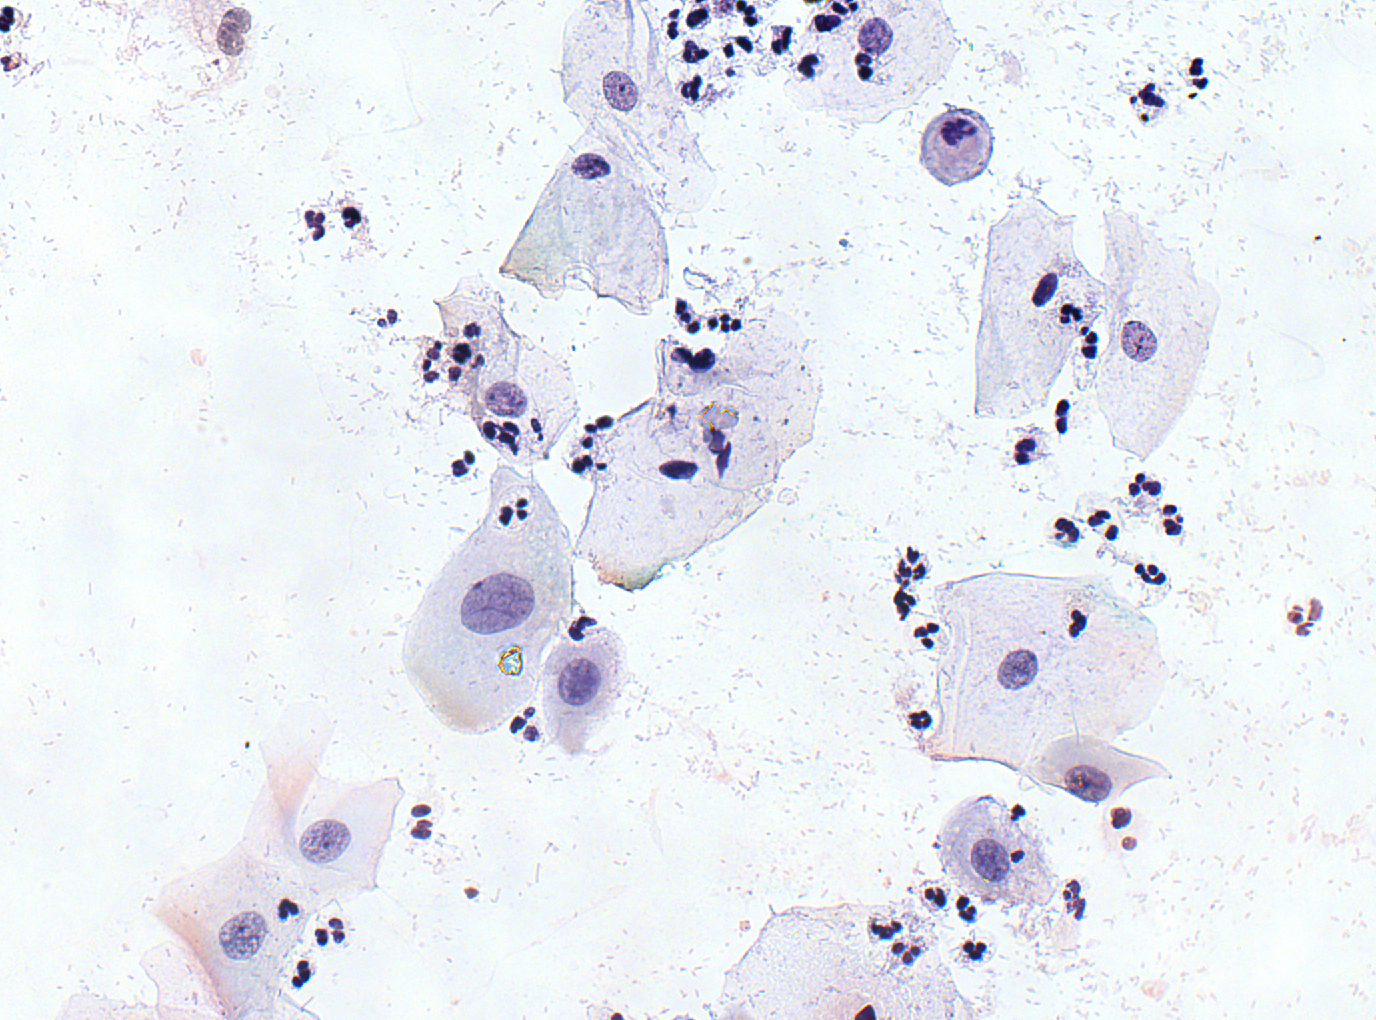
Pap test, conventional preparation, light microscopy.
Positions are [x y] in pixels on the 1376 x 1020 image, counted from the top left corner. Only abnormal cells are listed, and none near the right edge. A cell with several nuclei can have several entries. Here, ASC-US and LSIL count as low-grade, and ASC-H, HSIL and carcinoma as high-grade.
1. Atypical or low-grade squamous change (ASC-US or LSIL): [498 598]
Highest grade among these cells: low-grade (ASC-US or LSIL).